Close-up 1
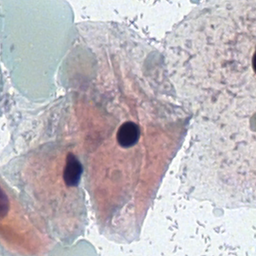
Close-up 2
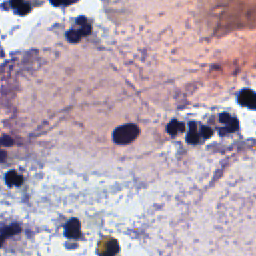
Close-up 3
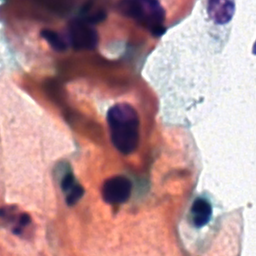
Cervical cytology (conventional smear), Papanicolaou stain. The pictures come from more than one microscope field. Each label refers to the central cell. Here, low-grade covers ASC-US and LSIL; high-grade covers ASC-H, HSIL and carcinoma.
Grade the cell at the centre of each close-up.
Close-up 1: NILM
Close-up 2: NILM
Close-up 3: low-grade range, ASC-US to LSIL